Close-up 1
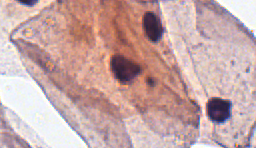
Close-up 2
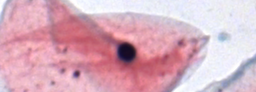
Conventional Pap smear, Papanicolaou stain, 40x objective.
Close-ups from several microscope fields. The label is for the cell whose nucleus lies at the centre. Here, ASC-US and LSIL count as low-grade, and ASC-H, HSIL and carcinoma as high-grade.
Close-up 1: NILM
Close-up 2: NILM